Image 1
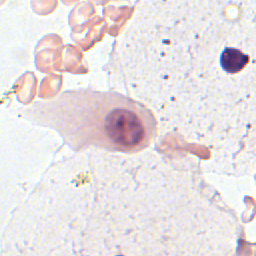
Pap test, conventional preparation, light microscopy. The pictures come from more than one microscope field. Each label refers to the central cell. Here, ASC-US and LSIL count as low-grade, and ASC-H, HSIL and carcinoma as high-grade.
Seen here: NILM.
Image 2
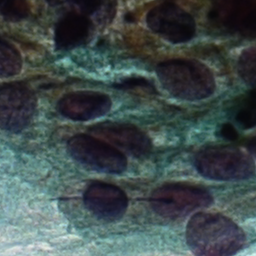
Seen here: high-grade squamous abnormality (ASC-H, HSIL or carcinoma).
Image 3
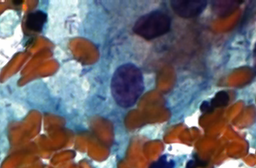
Classified as NILM.